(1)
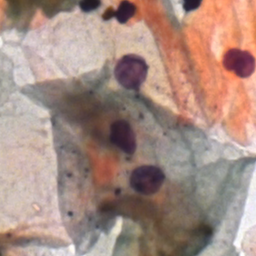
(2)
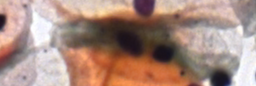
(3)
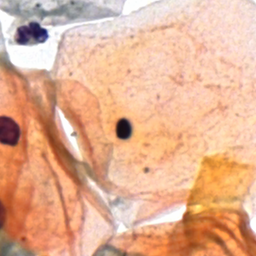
Pap test, conventional preparation, light microscopy.
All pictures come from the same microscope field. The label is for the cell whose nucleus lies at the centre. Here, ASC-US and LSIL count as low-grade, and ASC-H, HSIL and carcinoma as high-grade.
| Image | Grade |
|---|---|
| 1 | negative for intraepithelial lesion or malignancy (NILM) |
| 2 | negative for intraepithelial lesion or malignancy (NILM) |
| 3 | negative for intraepithelial lesion or malignancy (NILM) |